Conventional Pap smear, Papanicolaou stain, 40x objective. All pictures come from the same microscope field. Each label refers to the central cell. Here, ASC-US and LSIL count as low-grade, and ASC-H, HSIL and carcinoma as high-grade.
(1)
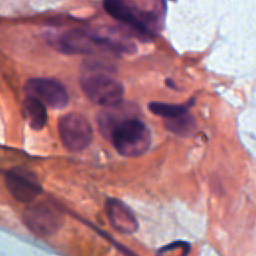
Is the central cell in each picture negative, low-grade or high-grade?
Seen here: negative for intraepithelial lesion or malignancy (NILM).
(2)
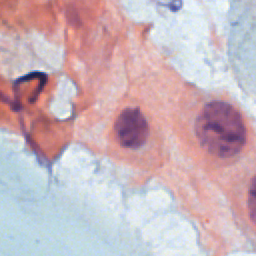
Negative for intraepithelial lesion or malignancy (NILM).
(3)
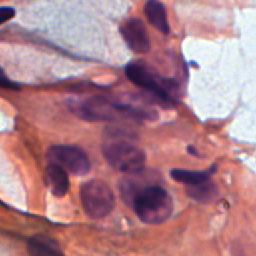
Classified as negative for intraepithelial lesion or malignancy (NILM).
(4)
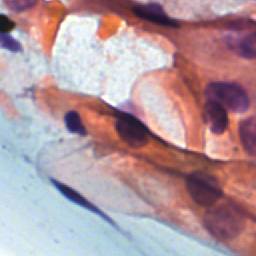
Interpretation: negative for intraepithelial lesion or malignancy (NILM).
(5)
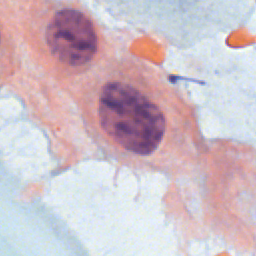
Seen here: low-grade range, ASC-US to LSIL.
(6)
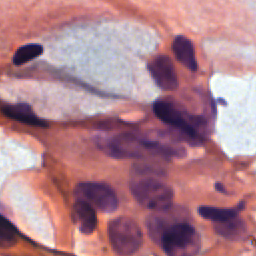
Seen here: negative for intraepithelial lesion or malignancy (NILM).